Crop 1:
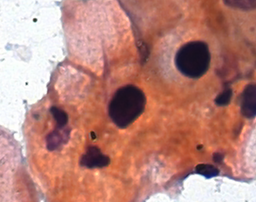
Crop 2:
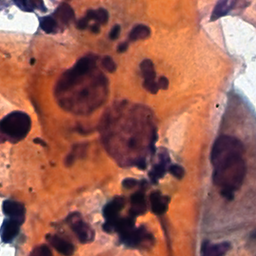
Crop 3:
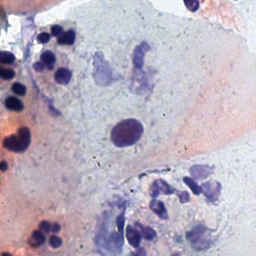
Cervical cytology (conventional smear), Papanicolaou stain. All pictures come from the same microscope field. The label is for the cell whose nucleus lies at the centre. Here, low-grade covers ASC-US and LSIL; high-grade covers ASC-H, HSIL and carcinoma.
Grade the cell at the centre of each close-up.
Crop 1: low-grade range, ASC-US to LSIL
Crop 2: low-grade range, ASC-US to LSIL
Crop 3: negative for intraepithelial lesion or malignancy (NILM)